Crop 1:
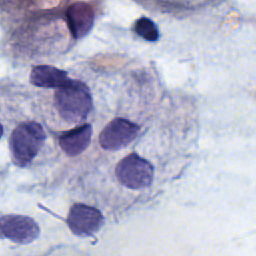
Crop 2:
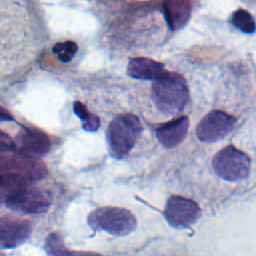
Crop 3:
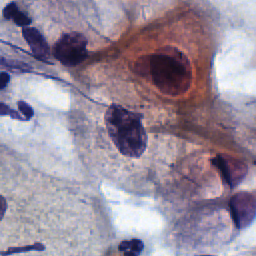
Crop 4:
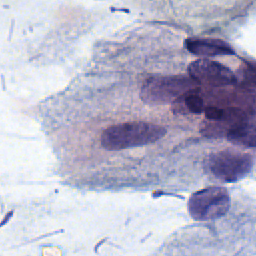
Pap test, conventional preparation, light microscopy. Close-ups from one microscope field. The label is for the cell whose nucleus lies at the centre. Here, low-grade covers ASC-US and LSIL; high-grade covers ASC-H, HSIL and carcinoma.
Crop 1: negative (NILM)
Crop 2: negative (NILM)
Crop 3: negative (NILM)
Crop 4: negative (NILM)